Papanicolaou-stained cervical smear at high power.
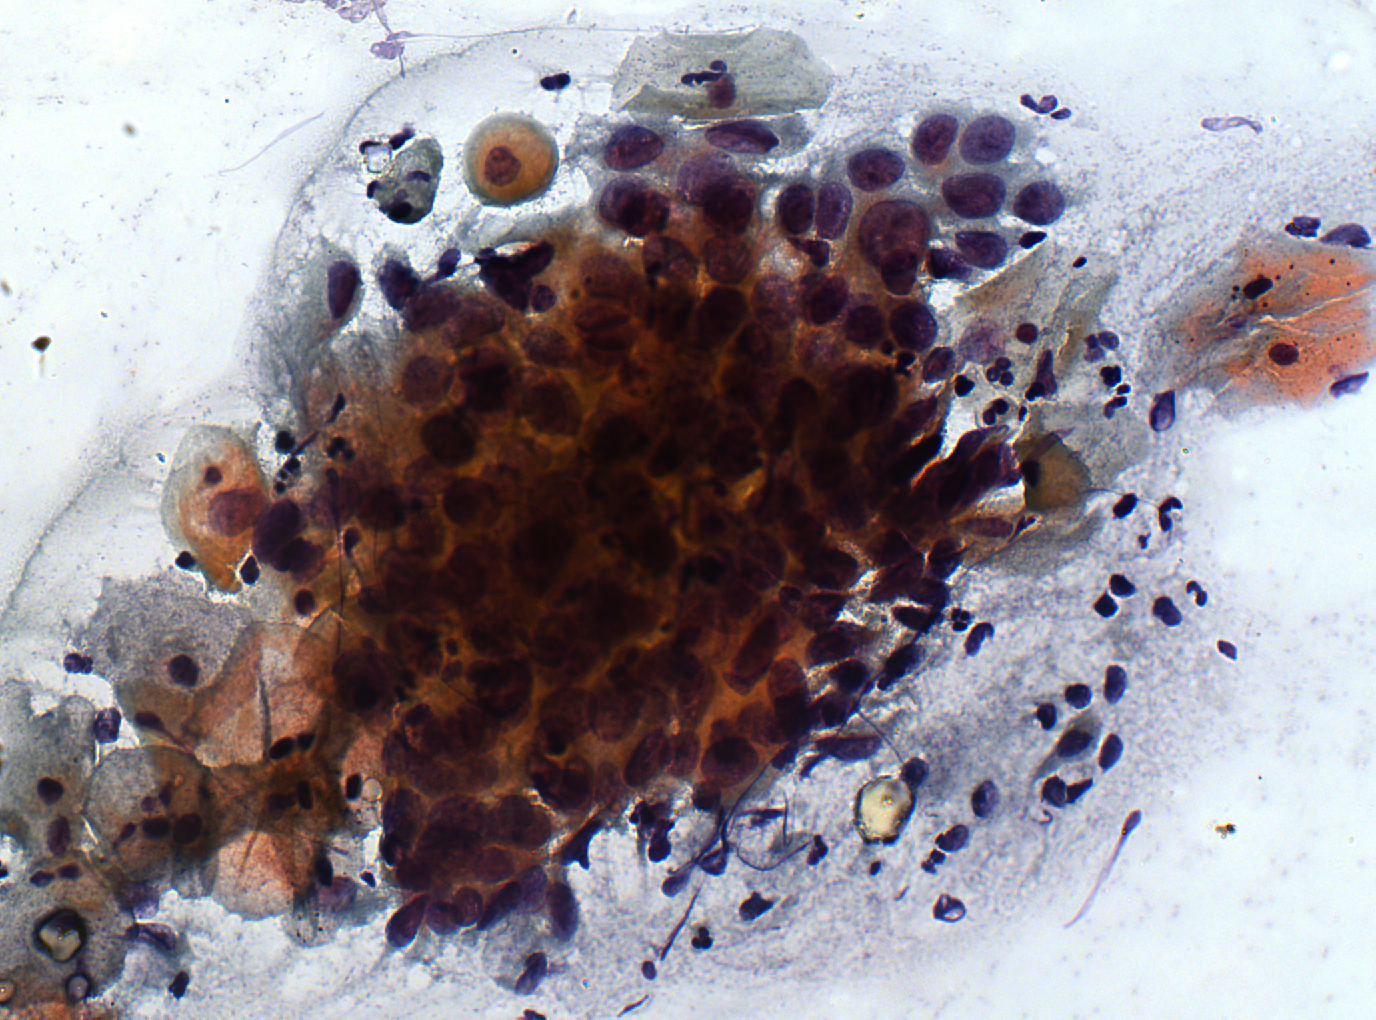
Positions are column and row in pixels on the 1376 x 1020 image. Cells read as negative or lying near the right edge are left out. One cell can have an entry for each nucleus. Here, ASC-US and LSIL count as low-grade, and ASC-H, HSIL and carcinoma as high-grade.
High-grade (ASC-H or worse): column 758, row 137; column 988, row 139; column 650, row 143; column 940, row 145; column 883, row 159; column 705, row 177; column 974, row 185; column 629, row 187; column 793, row 199; column 1030, row 200; column 658, row 205; column 737, row 207; column 834, row 218; column 902, row 229; column 974, row 247; column 657, row 254; column 538, row 259; column 728, row 259; column 898, row 270; column 599, row 273; column 510, row 279; column 399, row 287; column 828, row 302; column 434, row 303; column 773, row 303; column 600, row 310; column 725, row 313; column 484, row 317; column 874, row 327; column 920, row 332; column 547, row 344; column 938, row 369; column 650, row 373; column 430, row 377; column 494, row 379; column 737, row 381; column 859, row 399; column 799, row 403; column 543, row 404; column 917, row 421; column 437, row 429; column 663, row 455; column 912, row 461; column 983, row 477; column 947, row 486; column 569, row 494; column 472, row 499; column 344, row 505; column 382, row 507; column 429, row 524; column 269, row 530; column 659, row 550; column 537, row 554; column 762, row 556; column 943, row 556; column 828, row 564; column 900, row 567; column 407, row 577; column 924, row 591; column 924, row 619; column 562, row 632; column 413, row 635; column 843, row 639; column 763, row 642; column 905, row 657; column 633, row 661; column 677, row 665; column 363, row 671; column 854, row 671; column 504, row 687; column 789, row 693; column 758, row 724; column 847, row 745; column 648, row 749; column 687, row 749; column 725, row 769; column 578, row 788; column 518, row 810; column 413, row 814; column 463, row 819; column 535, row 824; column 585, row 834; column 439, row 855; column 497, row 867; column 413, row 874; column 543, row 884; column 472, row 899; column 497, row 908; column 564, row 909; column 419, row 913; column 448, row 914
Low-grade: column 334, row 286; column 233, row 510
Most severe finding listed: high-grade (ASC-H or worse).